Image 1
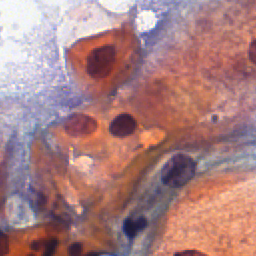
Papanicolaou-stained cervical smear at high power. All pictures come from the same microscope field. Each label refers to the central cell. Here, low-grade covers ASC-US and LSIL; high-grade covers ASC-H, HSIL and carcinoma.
Seen here: negative (NILM).
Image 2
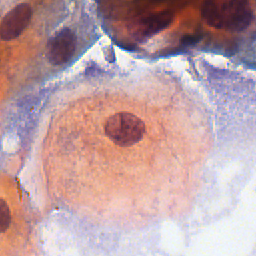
Read as negative (NILM).
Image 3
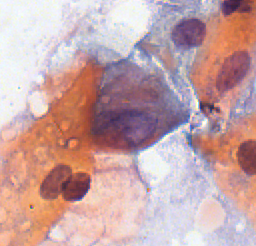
Classified as low-grade range, ASC-US to LSIL.
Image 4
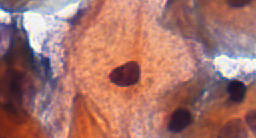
Negative (NILM).
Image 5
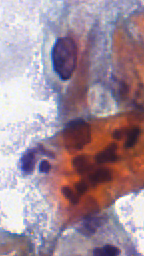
Classified as negative (NILM).
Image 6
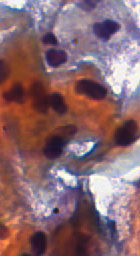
Seen here: negative (NILM).